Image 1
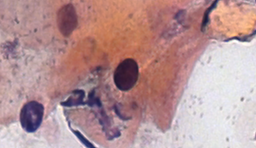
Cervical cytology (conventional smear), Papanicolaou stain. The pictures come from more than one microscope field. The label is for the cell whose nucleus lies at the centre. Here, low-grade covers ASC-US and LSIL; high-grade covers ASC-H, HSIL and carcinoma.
Grade: negative (NILM)
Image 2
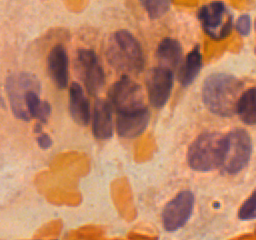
Grade: negative (NILM)
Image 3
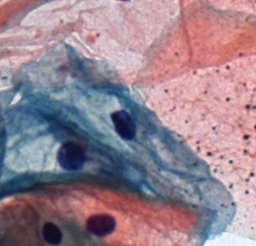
Grade: negative (NILM)
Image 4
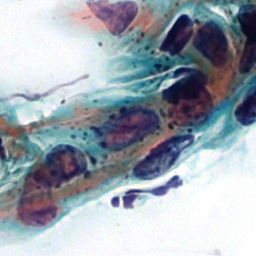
Grade: high-grade squamous abnormality (ASC-H, HSIL or carcinoma)
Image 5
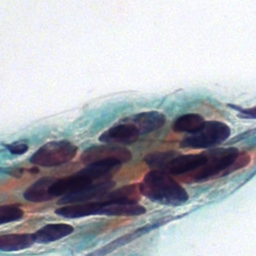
Grade: high-grade squamous abnormality (ASC-H, HSIL or carcinoma)